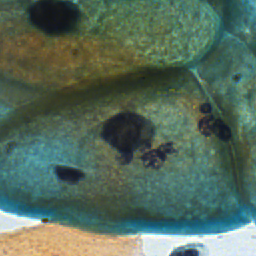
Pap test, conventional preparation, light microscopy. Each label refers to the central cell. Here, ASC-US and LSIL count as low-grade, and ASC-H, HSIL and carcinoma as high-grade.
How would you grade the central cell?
Atypical or low-grade squamous change (ASC-US or LSIL).